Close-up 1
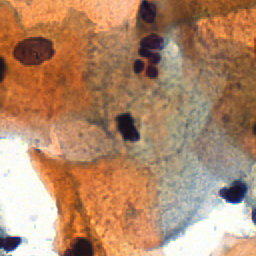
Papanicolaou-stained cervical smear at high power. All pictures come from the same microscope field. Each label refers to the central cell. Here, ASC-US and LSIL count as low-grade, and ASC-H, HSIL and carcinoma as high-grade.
NILM.
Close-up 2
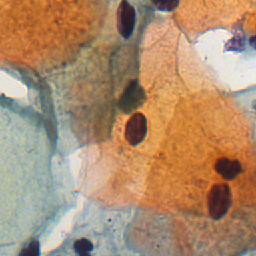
Interpretation: NILM.
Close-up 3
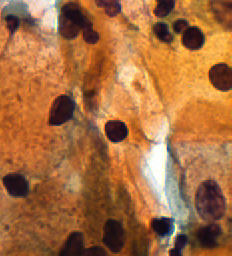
Classified as NILM.
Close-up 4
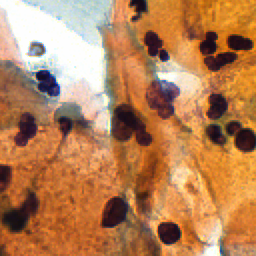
Classified as NILM.
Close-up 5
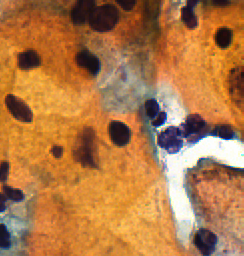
Interpretation: NILM.
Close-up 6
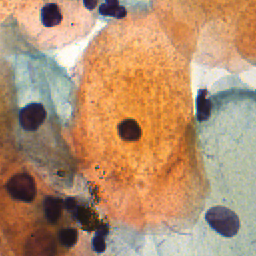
Seen here: NILM.